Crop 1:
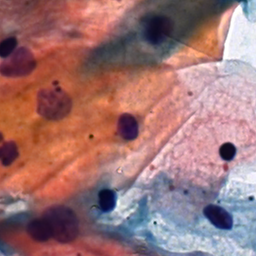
Pap test, conventional preparation, light microscopy.
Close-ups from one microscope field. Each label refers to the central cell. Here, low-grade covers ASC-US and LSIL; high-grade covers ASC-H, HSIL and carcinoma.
Read as NILM.
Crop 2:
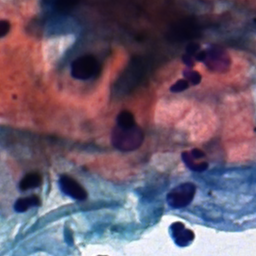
Read as NILM.